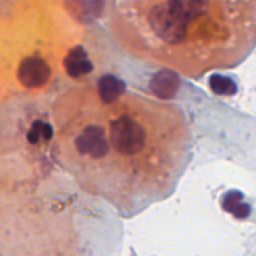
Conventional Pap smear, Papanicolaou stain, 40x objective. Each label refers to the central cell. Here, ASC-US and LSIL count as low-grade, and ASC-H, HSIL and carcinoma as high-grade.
Grade: NILM